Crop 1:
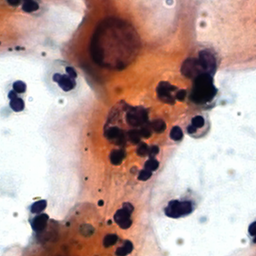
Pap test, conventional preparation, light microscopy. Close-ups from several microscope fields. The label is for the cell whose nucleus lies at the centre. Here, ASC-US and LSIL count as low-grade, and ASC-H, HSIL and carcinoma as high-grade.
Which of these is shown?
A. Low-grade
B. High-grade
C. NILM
A. Low-grade
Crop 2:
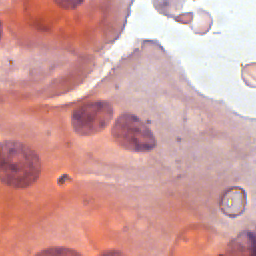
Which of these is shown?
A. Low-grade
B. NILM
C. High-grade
A. Low-grade